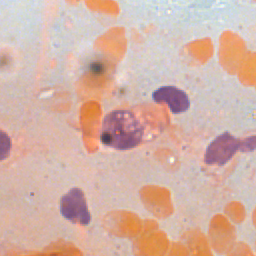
Papanicolaou-stained cervical smear at high power.
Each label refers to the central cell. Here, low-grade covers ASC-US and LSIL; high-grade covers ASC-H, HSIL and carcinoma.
Grade: negative (NILM)